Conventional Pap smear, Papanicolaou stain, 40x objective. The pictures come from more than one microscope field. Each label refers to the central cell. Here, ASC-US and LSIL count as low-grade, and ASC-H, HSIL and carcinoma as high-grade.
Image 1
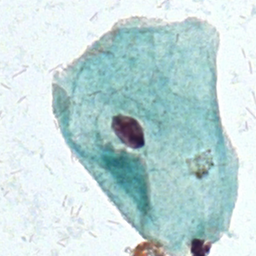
Interpretation: negative for intraepithelial lesion or malignancy (NILM).
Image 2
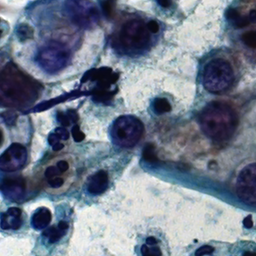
Interpretation: high-grade range, ASC-H to squamous cell carcinoma.
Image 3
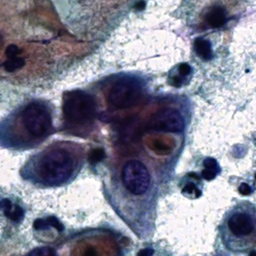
Seen here: high-grade range, ASC-H to squamous cell carcinoma.
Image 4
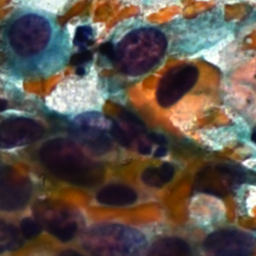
High-grade range, ASC-H to squamous cell carcinoma.
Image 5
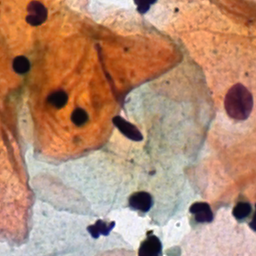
Seen here: negative for intraepithelial lesion or malignancy (NILM).